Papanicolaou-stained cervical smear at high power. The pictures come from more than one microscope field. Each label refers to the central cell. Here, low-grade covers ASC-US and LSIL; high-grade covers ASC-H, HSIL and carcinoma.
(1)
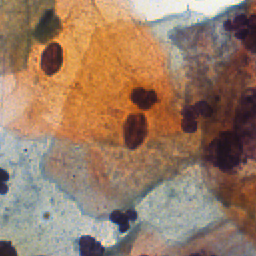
NILM.
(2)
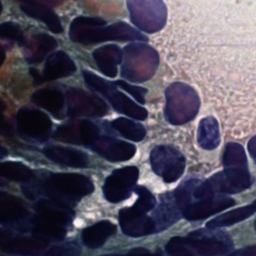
High-grade range, ASC-H to squamous cell carcinoma.
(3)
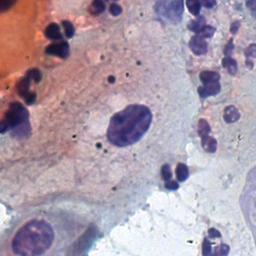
Classified as low-grade (ASC-US or LSIL).
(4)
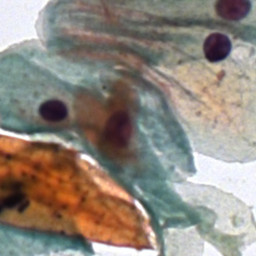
Seen here: NILM.
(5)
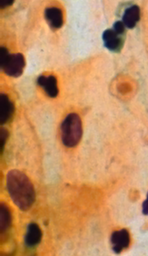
Classified as NILM.
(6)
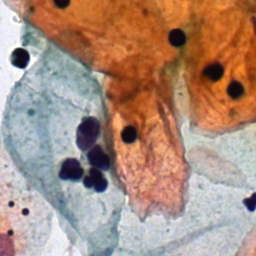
Seen here: NILM.
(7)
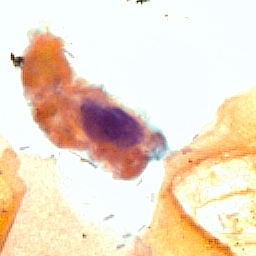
Low-grade (ASC-US or LSIL).
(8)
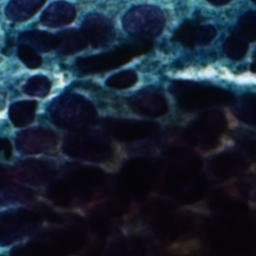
Interpretation: high-grade range, ASC-H to squamous cell carcinoma.